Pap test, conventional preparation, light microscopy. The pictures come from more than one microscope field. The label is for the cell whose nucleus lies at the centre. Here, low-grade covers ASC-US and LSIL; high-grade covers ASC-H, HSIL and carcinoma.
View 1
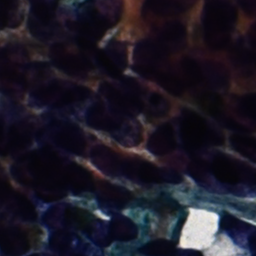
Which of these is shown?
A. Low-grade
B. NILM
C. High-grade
C. High-grade
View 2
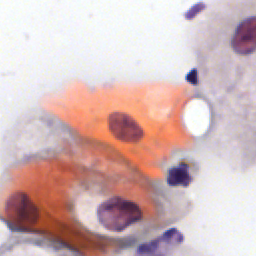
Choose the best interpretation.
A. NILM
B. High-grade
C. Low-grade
A. NILM